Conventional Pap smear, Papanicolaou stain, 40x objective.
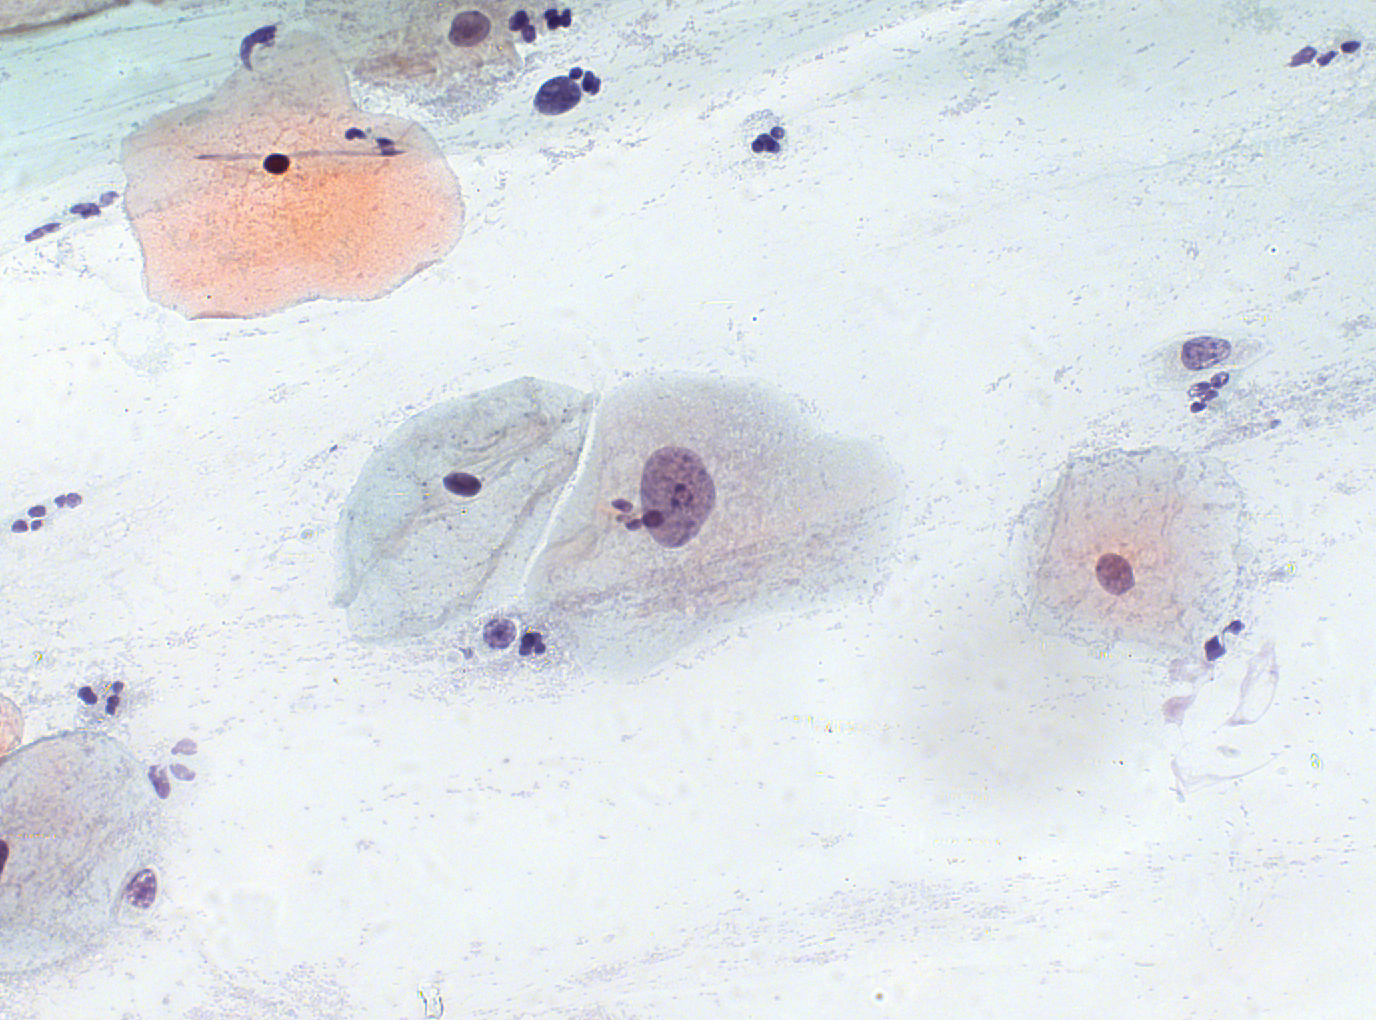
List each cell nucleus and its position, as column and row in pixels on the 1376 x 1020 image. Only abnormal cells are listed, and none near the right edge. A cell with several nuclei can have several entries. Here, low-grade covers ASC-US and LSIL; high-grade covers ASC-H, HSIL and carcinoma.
- column 680, row 501: atypical or low-grade squamous change (ASC-US or LSIL)
Most severe finding listed: low-grade (ASC-US or LSIL).